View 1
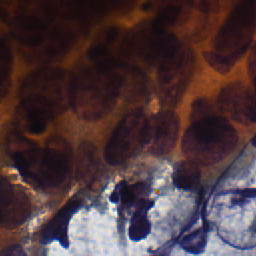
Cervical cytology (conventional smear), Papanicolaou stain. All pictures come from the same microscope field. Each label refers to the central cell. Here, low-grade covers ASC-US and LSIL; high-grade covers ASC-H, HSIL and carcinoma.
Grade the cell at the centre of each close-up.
Classified as high-grade (ASC-H or worse).
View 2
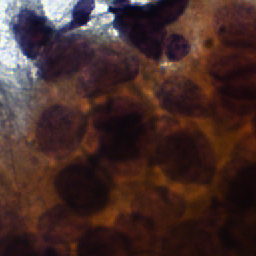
High-grade (ASC-H or worse).
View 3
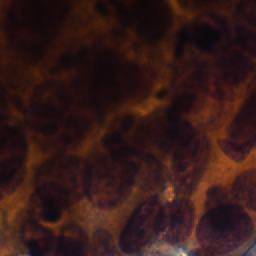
Seen here: high-grade (ASC-H or worse).
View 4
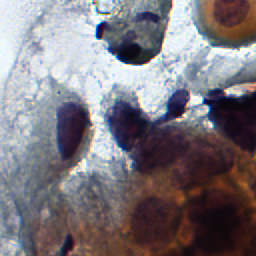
Interpretation: high-grade (ASC-H or worse).